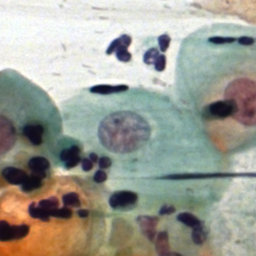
Papanicolaou-stained cervical smear at high power.
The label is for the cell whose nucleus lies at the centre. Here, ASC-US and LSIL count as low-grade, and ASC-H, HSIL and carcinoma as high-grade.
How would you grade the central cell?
Classified as low-grade range, ASC-US to LSIL.